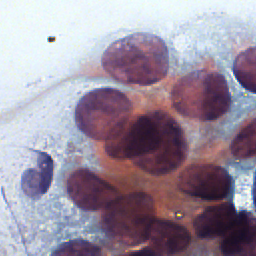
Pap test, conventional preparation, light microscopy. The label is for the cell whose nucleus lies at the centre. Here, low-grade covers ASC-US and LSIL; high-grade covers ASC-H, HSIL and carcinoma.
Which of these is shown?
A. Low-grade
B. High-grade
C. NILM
B. High-grade